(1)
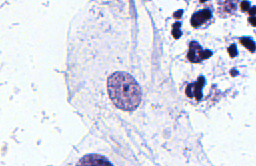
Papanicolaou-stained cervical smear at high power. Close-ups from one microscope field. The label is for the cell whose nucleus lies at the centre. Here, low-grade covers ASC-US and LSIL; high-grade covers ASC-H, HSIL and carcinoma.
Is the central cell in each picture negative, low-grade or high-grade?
Classified as negative (NILM).
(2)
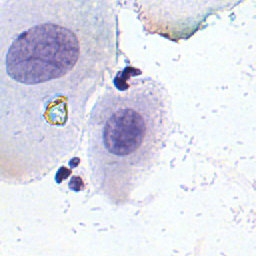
Negative (NILM).